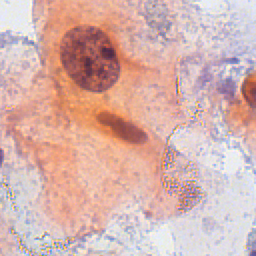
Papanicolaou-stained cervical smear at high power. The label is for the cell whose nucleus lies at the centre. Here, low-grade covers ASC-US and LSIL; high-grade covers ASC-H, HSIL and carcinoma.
Grade: negative (NILM)